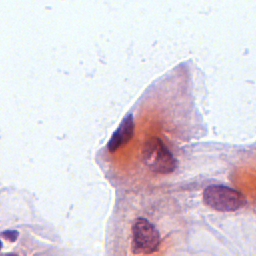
Cervical cytology (conventional smear), Papanicolaou stain.
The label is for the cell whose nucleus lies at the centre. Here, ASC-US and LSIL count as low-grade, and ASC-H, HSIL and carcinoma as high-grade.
Low-grade (ASC-US or LSIL).